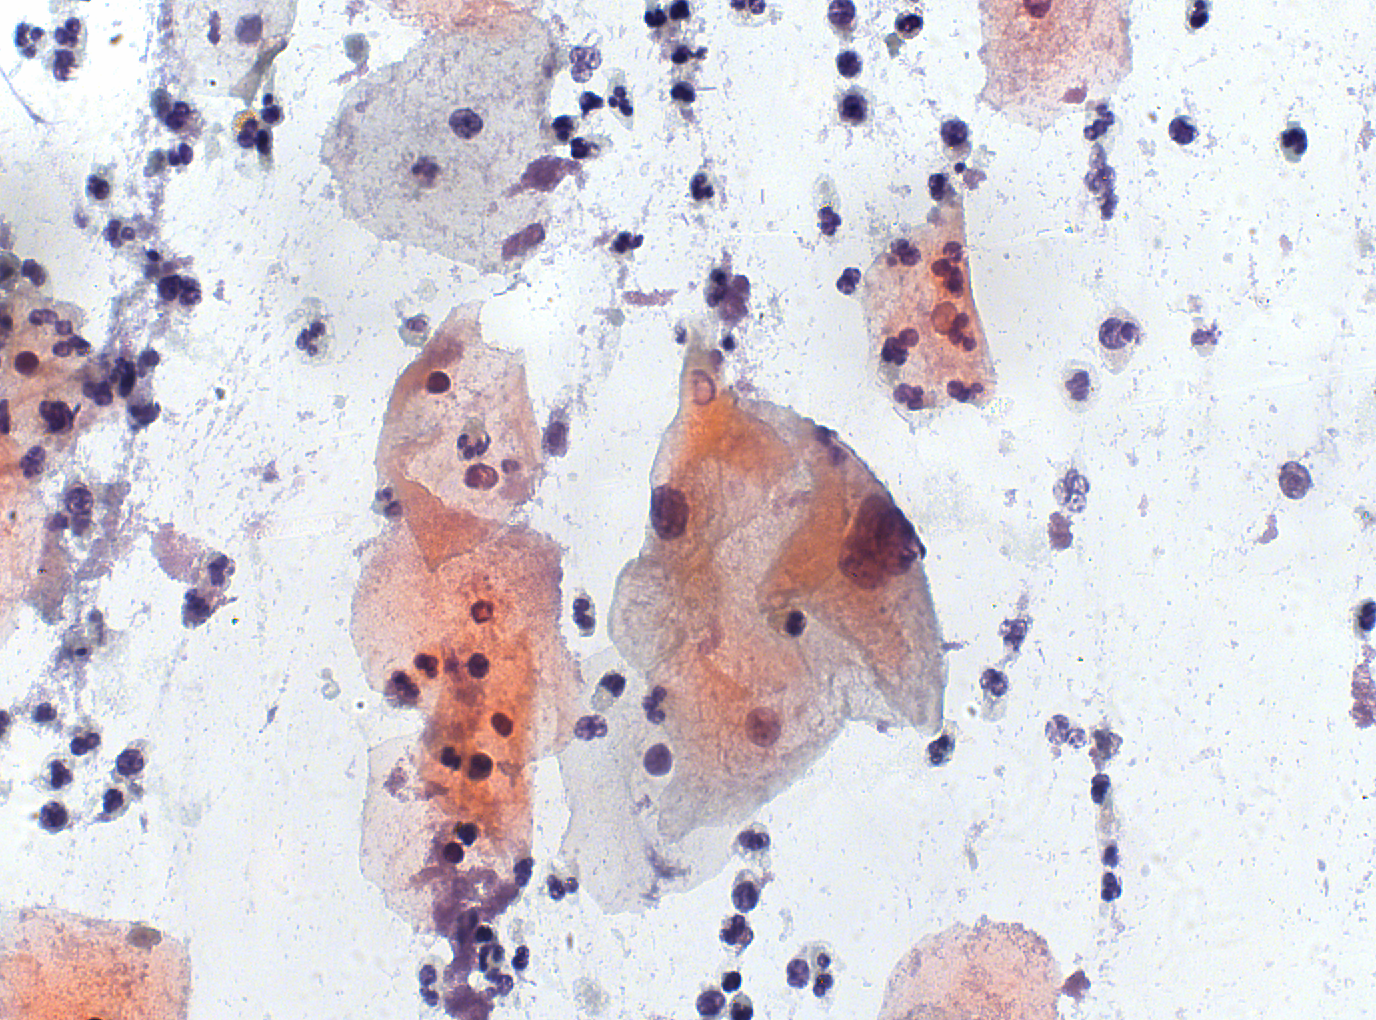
Papanicolaou-stained cervical smear at high power.
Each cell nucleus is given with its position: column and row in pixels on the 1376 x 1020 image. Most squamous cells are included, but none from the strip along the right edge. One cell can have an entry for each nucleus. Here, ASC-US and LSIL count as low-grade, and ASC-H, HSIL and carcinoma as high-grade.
NILM at column 1042, row 2
NILM at column 257, row 22
NILM at column 474, row 118
NILM at column 952, row 319
NILM at column 23, row 363
NILM at column 442, row 389
NILM at column 483, row 478
Low-grade at column 678, row 510
Low-grade at column 874, row 519
Low-grade at column 898, row 549
Low-grade at column 864, row 567
NILM at column 480, row 667
NILM at column 507, row 720
NILM at column 764, row 732
NILM at column 658, row 756
NILM at column 458, row 850
Listed nuclei by grade: 12 NILM and 4 low-grade.
Most severe finding listed: low-grade (ASC-US or LSIL).